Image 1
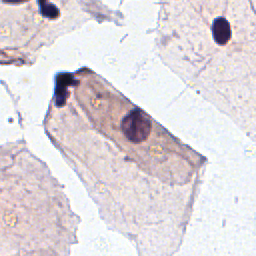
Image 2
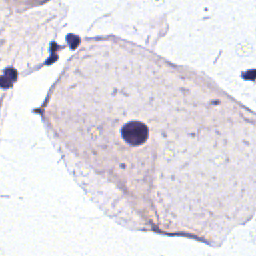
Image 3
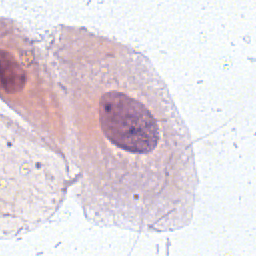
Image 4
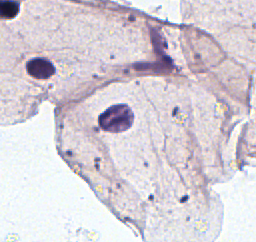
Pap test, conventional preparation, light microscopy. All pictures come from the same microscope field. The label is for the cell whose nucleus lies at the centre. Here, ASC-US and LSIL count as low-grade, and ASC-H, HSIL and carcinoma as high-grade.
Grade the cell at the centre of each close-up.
Image 1: negative for intraepithelial lesion or malignancy (NILM)
Image 2: negative for intraepithelial lesion or malignancy (NILM)
Image 3: low-grade
Image 4: negative for intraepithelial lesion or malignancy (NILM)